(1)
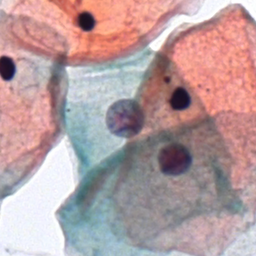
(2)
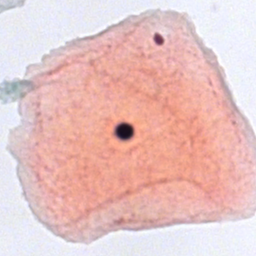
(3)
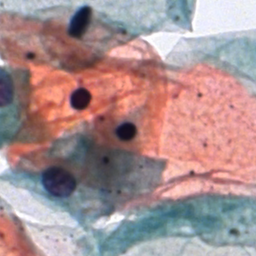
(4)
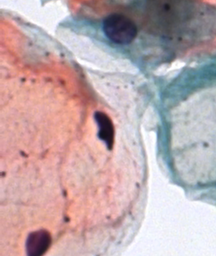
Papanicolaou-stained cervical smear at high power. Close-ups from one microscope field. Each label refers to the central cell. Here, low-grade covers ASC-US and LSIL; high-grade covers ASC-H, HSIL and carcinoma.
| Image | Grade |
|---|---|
| 1 | negative (NILM) |
| 2 | negative (NILM) |
| 3 | negative (NILM) |
| 4 | negative (NILM) |